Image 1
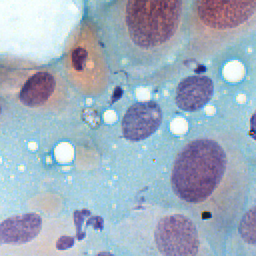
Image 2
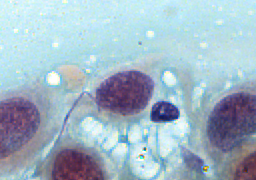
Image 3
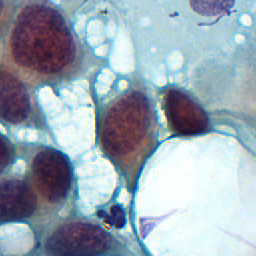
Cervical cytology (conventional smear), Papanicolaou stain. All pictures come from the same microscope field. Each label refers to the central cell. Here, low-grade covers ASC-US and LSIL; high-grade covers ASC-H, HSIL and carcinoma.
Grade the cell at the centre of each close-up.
Image 1: negative (NILM)
Image 2: high-grade
Image 3: high-grade